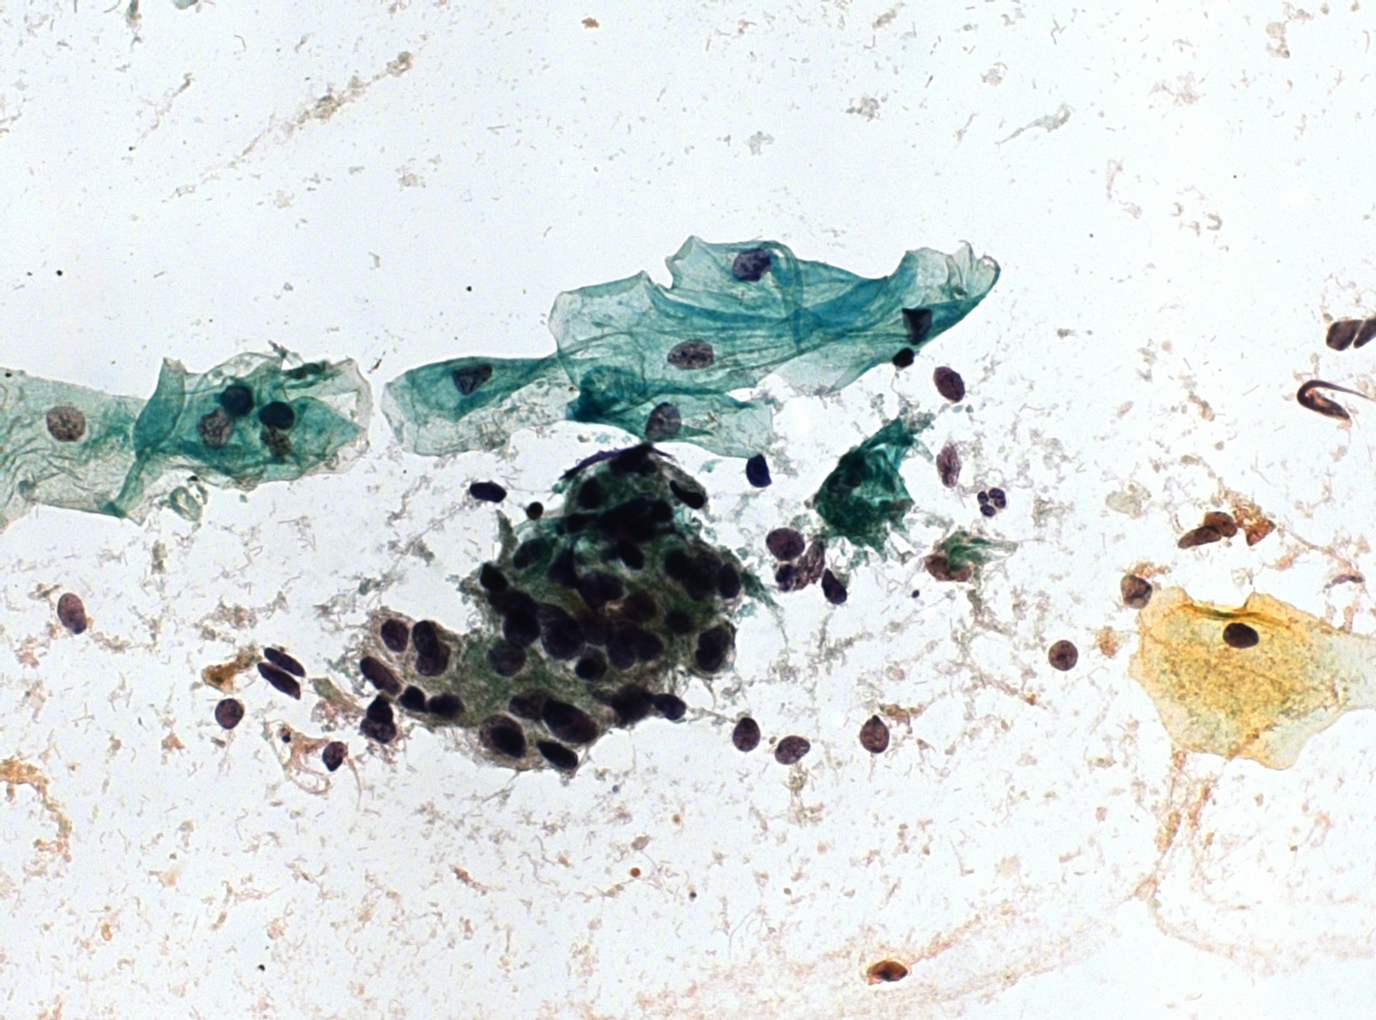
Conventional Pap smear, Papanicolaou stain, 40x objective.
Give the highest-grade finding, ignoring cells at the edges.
High-grade (ASC-H or worse).
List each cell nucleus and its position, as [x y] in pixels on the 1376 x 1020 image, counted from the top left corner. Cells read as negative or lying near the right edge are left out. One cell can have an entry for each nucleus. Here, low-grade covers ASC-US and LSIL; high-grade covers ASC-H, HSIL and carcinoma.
- [628 457]: high-grade
- [758 473]: high-grade
- [597 485]: high-grade
- [484 489]: high-grade
- [694 494]: high-grade
- [785 540]: high-grade
- [533 550]: high-grade
- [639 552]: high-grade
- [679 560]: high-grade
- [707 564]: high-grade
- [568 568]: high-grade
- [698 574]: high-grade
- [732 579]: high-grade
- [610 580]: high-grade
- [833 590]: high-grade
- [527 624]: high-grade
- [563 630]: high-grade
- [389 632]: high-grade
- [657 642]: high-grade
- [648 643]: high-grade
- [435 660]: high-grade
- [284 662]: high-grade
- [383 672]: high-grade
- [285 682]: high-grade
- [417 699]: high-grade
- [449 701]: high-grade
- [637 702]: high-grade
- [670 706]: high-grade
- [383 709]: high-grade
- [230 711]: high-grade
- [565 717]: high-grade
- [748 730]: high-grade
- [878 735]: high-grade
- [508 736]: high-grade
- [790 749]: high-grade
- [559 752]: high-grade